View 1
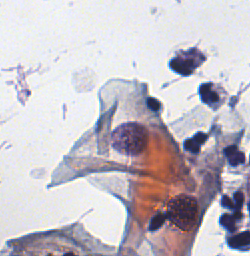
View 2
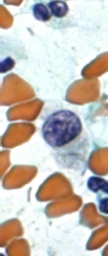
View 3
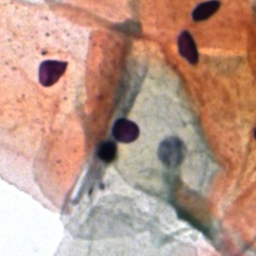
Cervical cytology (conventional smear), Papanicolaou stain.
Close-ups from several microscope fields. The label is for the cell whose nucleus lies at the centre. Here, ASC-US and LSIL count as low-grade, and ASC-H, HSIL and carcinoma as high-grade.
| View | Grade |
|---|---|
| 1 | negative for intraepithelial lesion or malignancy (NILM) |
| 2 | negative for intraepithelial lesion or malignancy (NILM) |
| 3 | negative for intraepithelial lesion or malignancy (NILM) |